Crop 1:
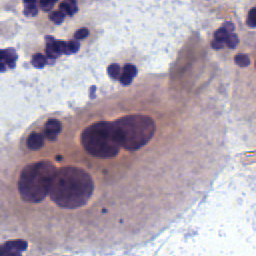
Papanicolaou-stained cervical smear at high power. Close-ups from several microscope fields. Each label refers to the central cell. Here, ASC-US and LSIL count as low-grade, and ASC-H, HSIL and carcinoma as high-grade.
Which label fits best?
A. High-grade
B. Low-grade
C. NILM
B. Low-grade
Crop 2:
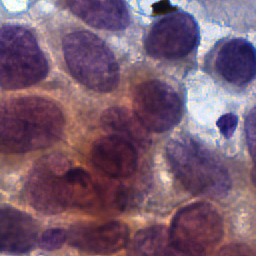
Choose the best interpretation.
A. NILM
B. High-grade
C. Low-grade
B. High-grade
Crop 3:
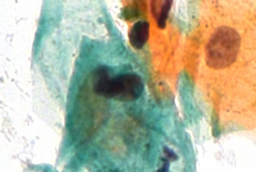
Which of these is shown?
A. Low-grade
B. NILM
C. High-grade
B. NILM